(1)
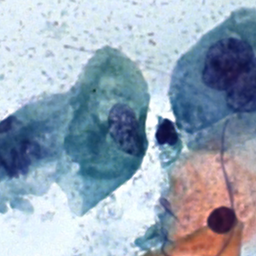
Pap test, conventional preparation, light microscopy.
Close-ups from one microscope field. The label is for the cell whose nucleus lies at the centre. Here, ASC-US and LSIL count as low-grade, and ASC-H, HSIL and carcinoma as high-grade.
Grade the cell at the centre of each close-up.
Low-grade range, ASC-US to LSIL.
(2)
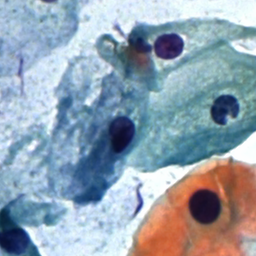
Classified as NILM.
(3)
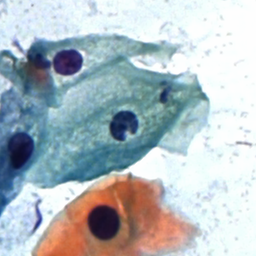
Read as NILM.
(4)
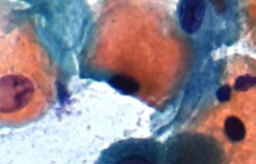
Interpretation: NILM.